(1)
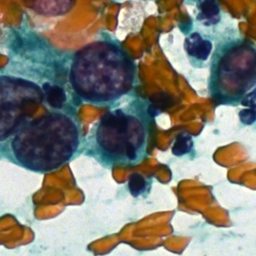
Pap test, conventional preparation, light microscopy.
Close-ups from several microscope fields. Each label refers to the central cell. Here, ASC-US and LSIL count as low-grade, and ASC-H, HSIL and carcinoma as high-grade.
Read as high-grade.
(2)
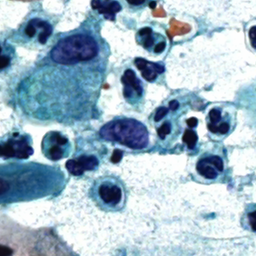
Seen here: high-grade.
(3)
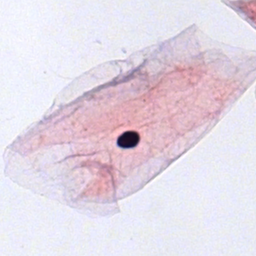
NILM.
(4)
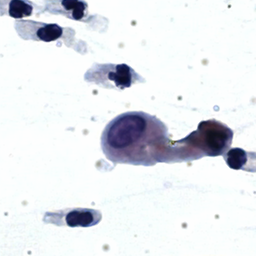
NILM.
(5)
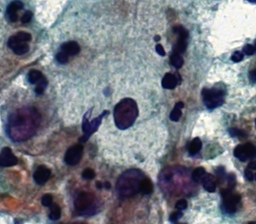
Interpretation: NILM.
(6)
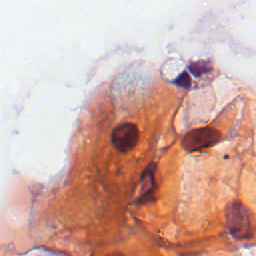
Read as NILM.
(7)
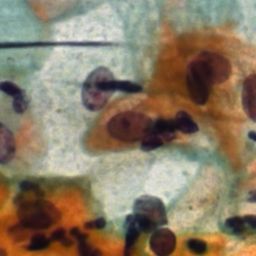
Interpretation: NILM.
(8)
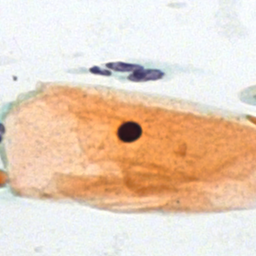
Seen here: NILM.